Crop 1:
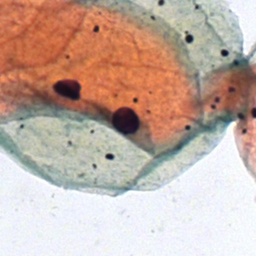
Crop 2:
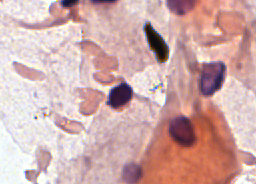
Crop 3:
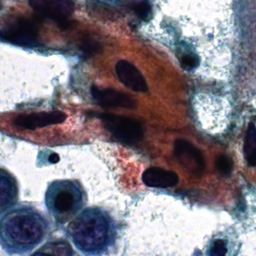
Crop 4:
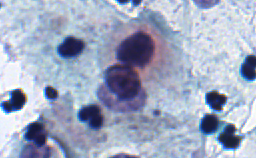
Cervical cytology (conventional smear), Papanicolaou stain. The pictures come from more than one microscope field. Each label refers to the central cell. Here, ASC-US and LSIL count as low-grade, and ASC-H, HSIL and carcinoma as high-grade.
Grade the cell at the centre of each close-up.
Crop 1: NILM
Crop 2: NILM
Crop 3: high-grade
Crop 4: NILM